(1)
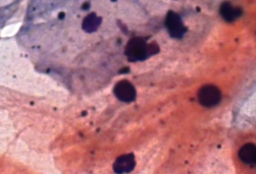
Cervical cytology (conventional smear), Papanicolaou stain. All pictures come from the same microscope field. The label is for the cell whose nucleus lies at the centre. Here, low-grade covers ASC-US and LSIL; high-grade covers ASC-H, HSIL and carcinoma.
Seen here: negative (NILM).
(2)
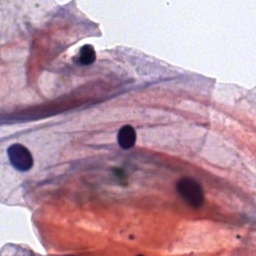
Negative (NILM).
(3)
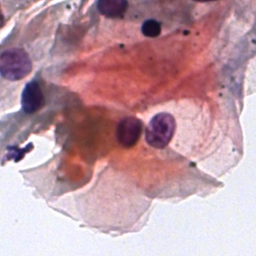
Read as negative (NILM).
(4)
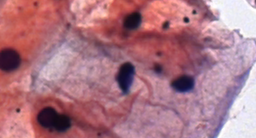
Classified as negative (NILM).
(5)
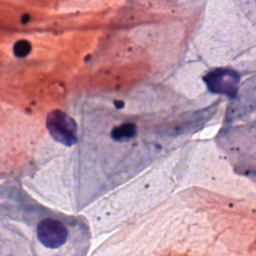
Interpretation: negative (NILM).